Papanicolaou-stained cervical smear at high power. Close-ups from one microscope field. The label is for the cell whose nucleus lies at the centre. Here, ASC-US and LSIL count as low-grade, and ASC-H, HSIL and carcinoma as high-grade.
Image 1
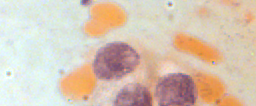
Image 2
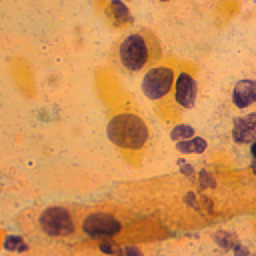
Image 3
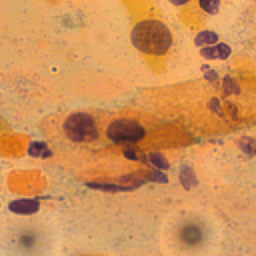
Image 1: negative (NILM)
Image 2: negative (NILM)
Image 3: negative (NILM)